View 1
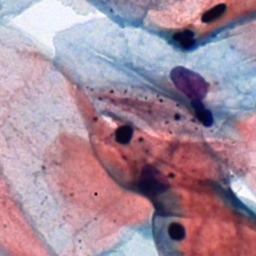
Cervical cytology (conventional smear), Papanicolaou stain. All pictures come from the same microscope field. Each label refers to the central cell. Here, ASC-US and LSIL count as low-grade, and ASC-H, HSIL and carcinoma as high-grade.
Read as negative (NILM).
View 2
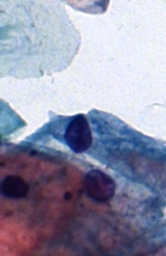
Interpretation: negative (NILM).
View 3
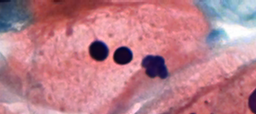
Read as negative (NILM).
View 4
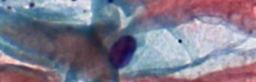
Seen here: negative (NILM).